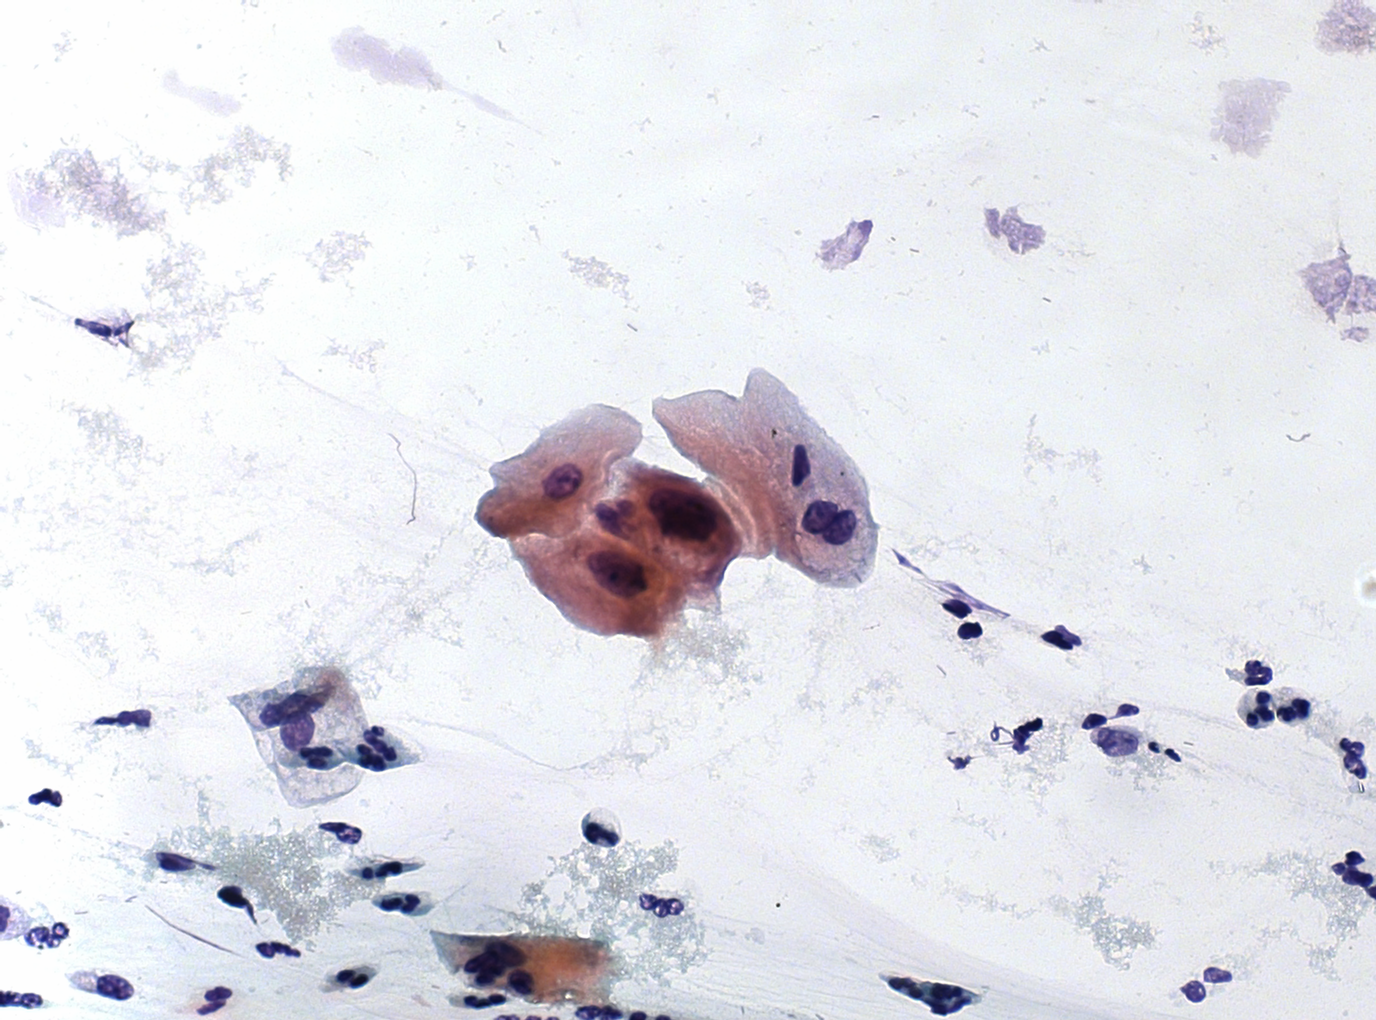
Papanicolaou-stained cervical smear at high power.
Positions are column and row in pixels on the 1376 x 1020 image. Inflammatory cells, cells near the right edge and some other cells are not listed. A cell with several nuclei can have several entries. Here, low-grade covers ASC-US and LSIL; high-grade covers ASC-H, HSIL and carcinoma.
- column 797, row 464: NILM
- column 562, row 477: NILM
- column 685, row 512: low-grade
- column 819, row 515: low-grade
- column 842, row 528: low-grade
- column 620, row 572: low-grade
- column 294, row 730: NILM
- column 507, row 955: NILM
Highest grade among these cells: low-grade (ASC-US or LSIL).